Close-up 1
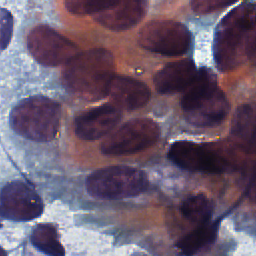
Cervical cytology (conventional smear), Papanicolaou stain.
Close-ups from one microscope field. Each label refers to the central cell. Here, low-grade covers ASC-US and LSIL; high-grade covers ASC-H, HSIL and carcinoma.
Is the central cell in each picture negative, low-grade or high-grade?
Interpretation: high-grade.
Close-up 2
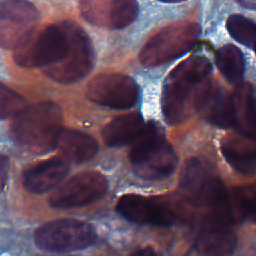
Read as high-grade.
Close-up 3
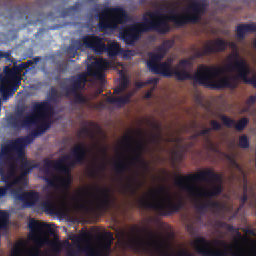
NILM.